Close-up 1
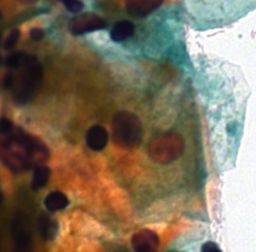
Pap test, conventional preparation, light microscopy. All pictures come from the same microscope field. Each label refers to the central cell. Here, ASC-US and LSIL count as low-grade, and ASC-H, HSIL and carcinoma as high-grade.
Seen here: negative for intraepithelial lesion or malignancy (NILM).
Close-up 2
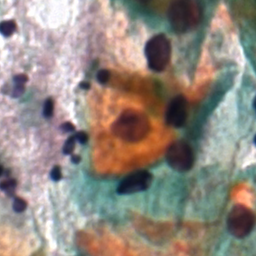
Interpretation: negative for intraepithelial lesion or malignancy (NILM).
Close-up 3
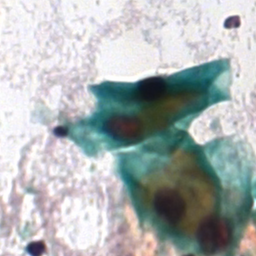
Negative for intraepithelial lesion or malignancy (NILM).
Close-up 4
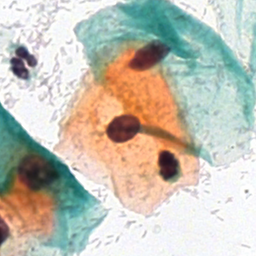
Classified as negative for intraepithelial lesion or malignancy (NILM).
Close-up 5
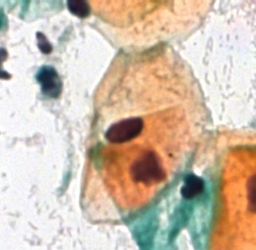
Negative for intraepithelial lesion or malignancy (NILM).
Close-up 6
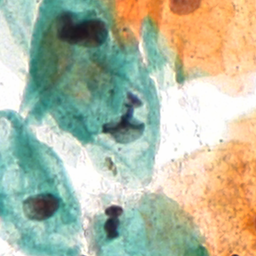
Interpretation: negative for intraepithelial lesion or malignancy (NILM).
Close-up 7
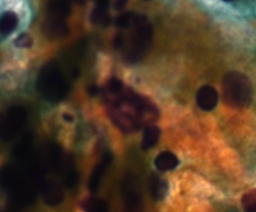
Read as low-grade.
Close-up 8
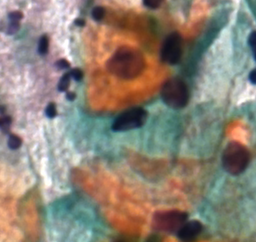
Negative for intraepithelial lesion or malignancy (NILM).